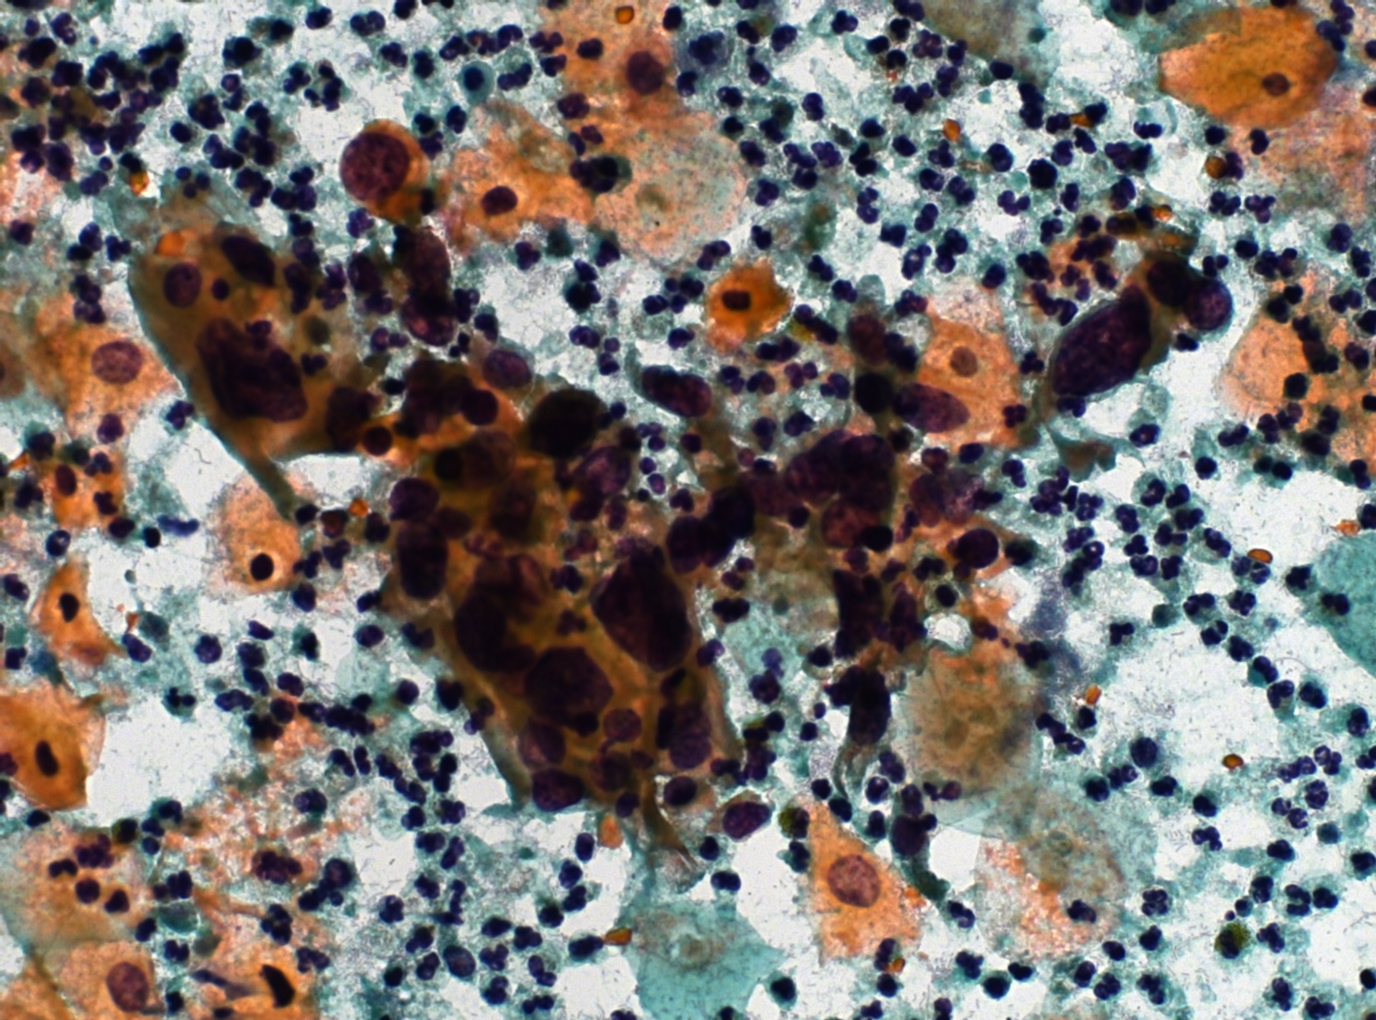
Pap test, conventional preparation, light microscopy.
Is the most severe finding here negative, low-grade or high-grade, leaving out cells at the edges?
High-grade (ASC-H or worse).
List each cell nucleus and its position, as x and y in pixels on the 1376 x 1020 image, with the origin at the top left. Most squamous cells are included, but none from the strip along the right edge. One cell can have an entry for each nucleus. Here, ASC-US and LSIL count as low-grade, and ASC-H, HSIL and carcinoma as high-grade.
- x=647, y=71: low-grade
- x=374, y=164: high-grade
- x=502, y=200: NILM
- x=251, y=256: high-grade
- x=431, y=261: high-grade
- x=1172, y=277: high-grade
- x=735, y=300: NILM
- x=1199, y=300: high-grade
- x=432, y=326: high-grade
- x=870, y=338: high-grade
- x=1098, y=351: high-grade
- x=119, y=357: low-grade
- x=964, y=361: NILM
- x=510, y=373: high-grade
- x=251, y=378: high-grade
- x=677, y=394: high-grade
- x=924, y=409: high-grade
- x=341, y=419: high-grade
- x=567, y=427: high-grade
- x=491, y=457: high-grade
- x=827, y=457: high-grade
- x=858, y=467: high-grade
- x=611, y=476: high-grade
- x=803, y=479: high-grade
- x=62, y=480: NILM
- x=414, y=488: high-grade
- x=926, y=493: high-grade
- x=959, y=500: high-grade
- x=846, y=518: high-grade
- x=719, y=530: high-grade
- x=683, y=538: high-grade
- x=980, y=547: high-grade
- x=417, y=559: high-grade
- x=260, y=566: NILM
- x=65, y=602: NILM
- x=651, y=616: high-grade
- x=906, y=619: high-grade
- x=858, y=620: high-grade
- x=476, y=632: high-grade
- x=566, y=683: high-grade
- x=873, y=707: high-grade
- x=633, y=721: high-grade
- x=687, y=721: high-grade
- x=542, y=748: high-grade
- x=690, y=758: high-grade
- x=42, y=760: NILM
- x=602, y=784: high-grade
- x=555, y=790: high-grade
- x=741, y=821: high-grade
- x=853, y=880: low-grade
- x=127, y=989: low-grade
Listed nuclei by grade: 40 high-grade, 7 NILM and 4 low-grade.